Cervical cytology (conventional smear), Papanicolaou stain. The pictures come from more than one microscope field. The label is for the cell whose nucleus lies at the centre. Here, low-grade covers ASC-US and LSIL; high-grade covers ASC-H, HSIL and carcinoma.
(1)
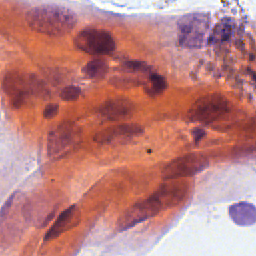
Interpretation: low-grade range, ASC-US to LSIL.
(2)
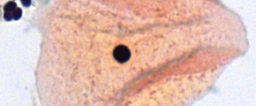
NILM.
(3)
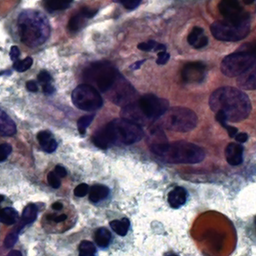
Read as high-grade (ASC-H or worse).
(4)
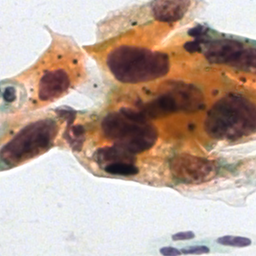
Classified as high-grade (ASC-H or worse).